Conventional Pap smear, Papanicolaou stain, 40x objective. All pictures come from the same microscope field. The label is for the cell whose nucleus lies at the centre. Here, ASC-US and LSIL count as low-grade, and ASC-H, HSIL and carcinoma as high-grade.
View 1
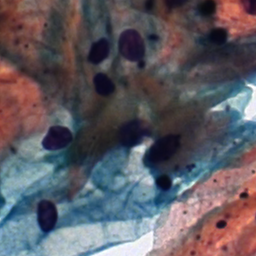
Read as negative (NILM).
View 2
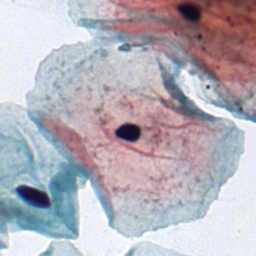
Negative (NILM).
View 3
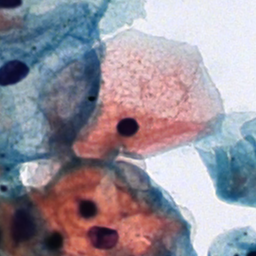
Seen here: negative (NILM).
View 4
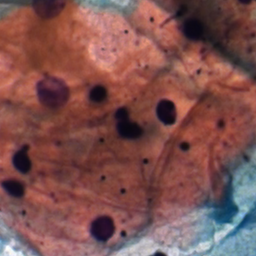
Negative (NILM).